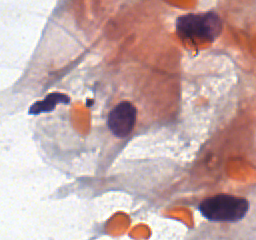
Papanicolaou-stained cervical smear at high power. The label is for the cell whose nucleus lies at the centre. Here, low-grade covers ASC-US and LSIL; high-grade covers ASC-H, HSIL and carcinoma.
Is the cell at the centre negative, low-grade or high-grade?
Seen here: NILM.